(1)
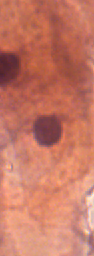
Cervical cytology (conventional smear), Papanicolaou stain.
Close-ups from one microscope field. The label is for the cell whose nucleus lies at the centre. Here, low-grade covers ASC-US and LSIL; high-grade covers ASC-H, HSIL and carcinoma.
Grade: negative for intraepithelial lesion or malignancy (NILM)
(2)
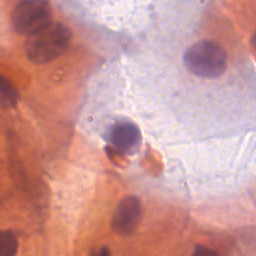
Grade: negative for intraepithelial lesion or malignancy (NILM)
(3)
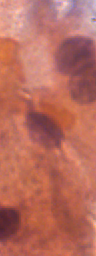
Grade: negative for intraepithelial lesion or malignancy (NILM)
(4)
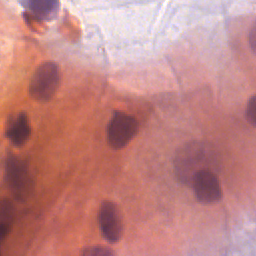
Grade: negative for intraepithelial lesion or malignancy (NILM)
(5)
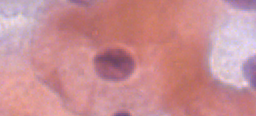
Grade: negative for intraepithelial lesion or malignancy (NILM)
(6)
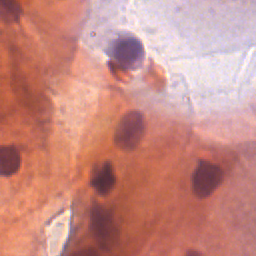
Grade: negative for intraepithelial lesion or malignancy (NILM)